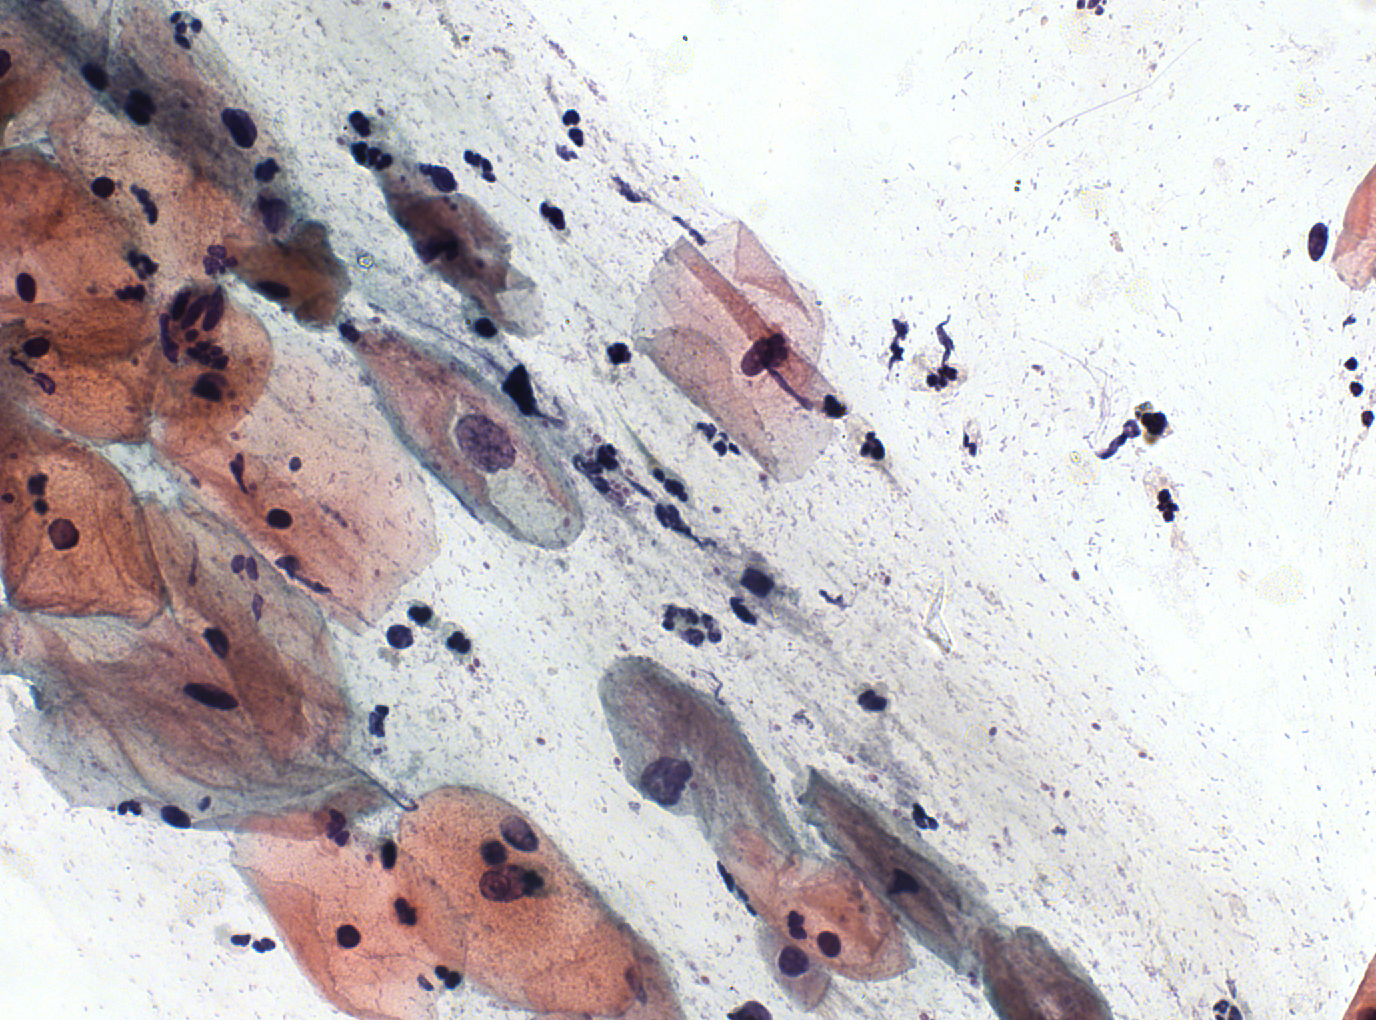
Pap test, conventional preparation, light microscopy.
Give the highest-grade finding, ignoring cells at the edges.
Low-grade (ASC-US or LSIL).
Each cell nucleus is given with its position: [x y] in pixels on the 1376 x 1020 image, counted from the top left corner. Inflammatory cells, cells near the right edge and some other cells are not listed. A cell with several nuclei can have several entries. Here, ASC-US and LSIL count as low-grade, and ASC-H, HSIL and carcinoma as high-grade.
Low-grade: [493 440]; [669 776]
NILM: [94 77]; [142 105]; [238 131]; [99 195]; [274 282]; [19 284]; [39 345]; [763 355]; [219 387]; [284 516]; [67 544]; [215 647]; [222 692]; [175 817]; [514 835]; [500 880]; [513 882]; [905 883]; [349 927]; [837 939]; [795 955]
Listed nuclei by grade: 21 NILM and 2 low-grade.